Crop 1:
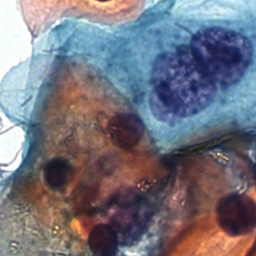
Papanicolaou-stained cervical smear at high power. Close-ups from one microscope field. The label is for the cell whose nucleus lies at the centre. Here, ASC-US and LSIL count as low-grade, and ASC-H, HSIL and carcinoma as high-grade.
Interpretation: negative (NILM).
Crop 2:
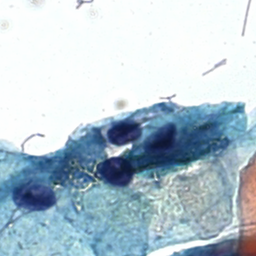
Read as negative (NILM).
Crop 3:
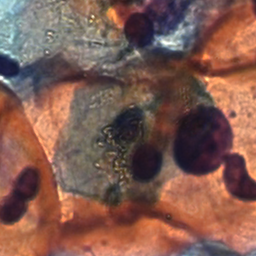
Read as negative (NILM).